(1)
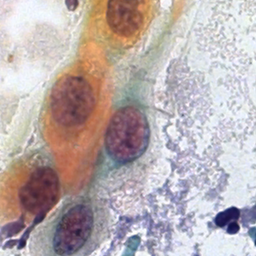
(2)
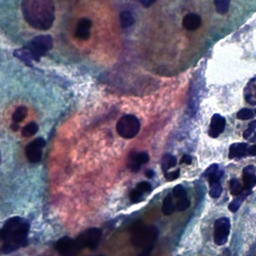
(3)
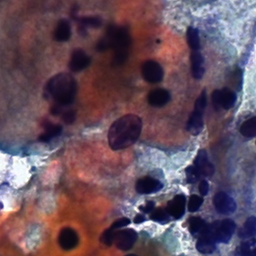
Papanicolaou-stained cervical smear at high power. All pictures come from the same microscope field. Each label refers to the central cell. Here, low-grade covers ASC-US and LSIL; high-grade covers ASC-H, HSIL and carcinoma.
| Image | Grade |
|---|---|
| 1 | negative for intraepithelial lesion or malignancy (NILM) |
| 2 | negative for intraepithelial lesion or malignancy (NILM) |
| 3 | negative for intraepithelial lesion or malignancy (NILM) |